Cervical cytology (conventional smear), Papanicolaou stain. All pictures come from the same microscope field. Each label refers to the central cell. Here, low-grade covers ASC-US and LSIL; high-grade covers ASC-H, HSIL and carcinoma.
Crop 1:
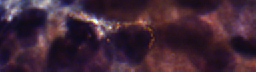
{"grade": "NILM"}
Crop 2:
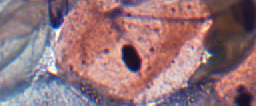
{"grade": "NILM"}
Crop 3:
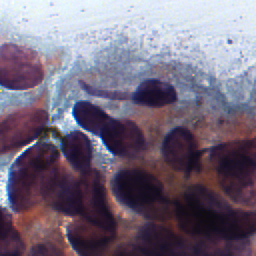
{"grade": "high-grade"}
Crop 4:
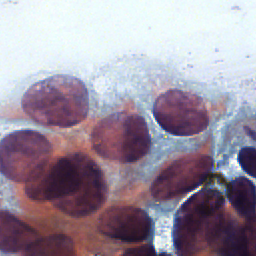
{"grade": "high-grade"}
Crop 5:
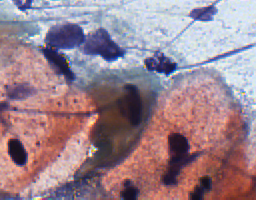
{"grade": "NILM"}
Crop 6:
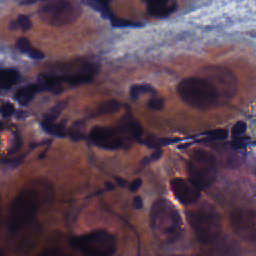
{"grade": "NILM"}